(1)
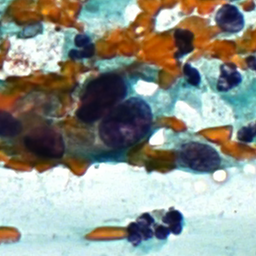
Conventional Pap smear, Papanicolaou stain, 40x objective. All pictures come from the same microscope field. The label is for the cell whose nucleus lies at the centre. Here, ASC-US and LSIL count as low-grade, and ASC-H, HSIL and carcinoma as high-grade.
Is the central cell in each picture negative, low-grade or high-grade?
High-grade squamous abnormality (ASC-H, HSIL or carcinoma).
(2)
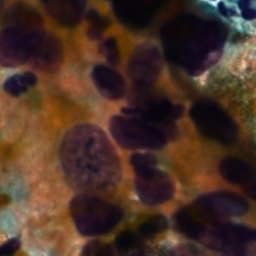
Seen here: high-grade squamous abnormality (ASC-H, HSIL or carcinoma).
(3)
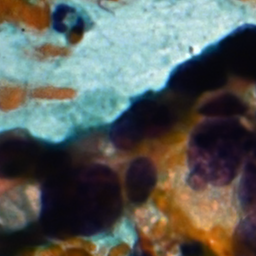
Interpretation: high-grade squamous abnormality (ASC-H, HSIL or carcinoma).
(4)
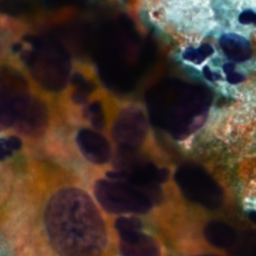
Classified as high-grade squamous abnormality (ASC-H, HSIL or carcinoma).
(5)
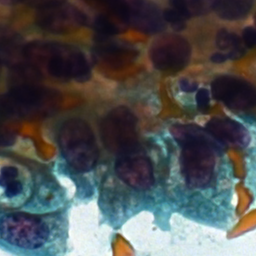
Classified as high-grade squamous abnormality (ASC-H, HSIL or carcinoma).
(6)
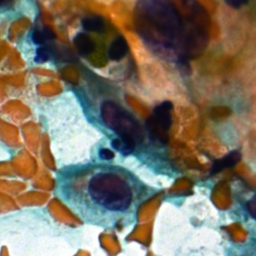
Seen here: high-grade squamous abnormality (ASC-H, HSIL or carcinoma).